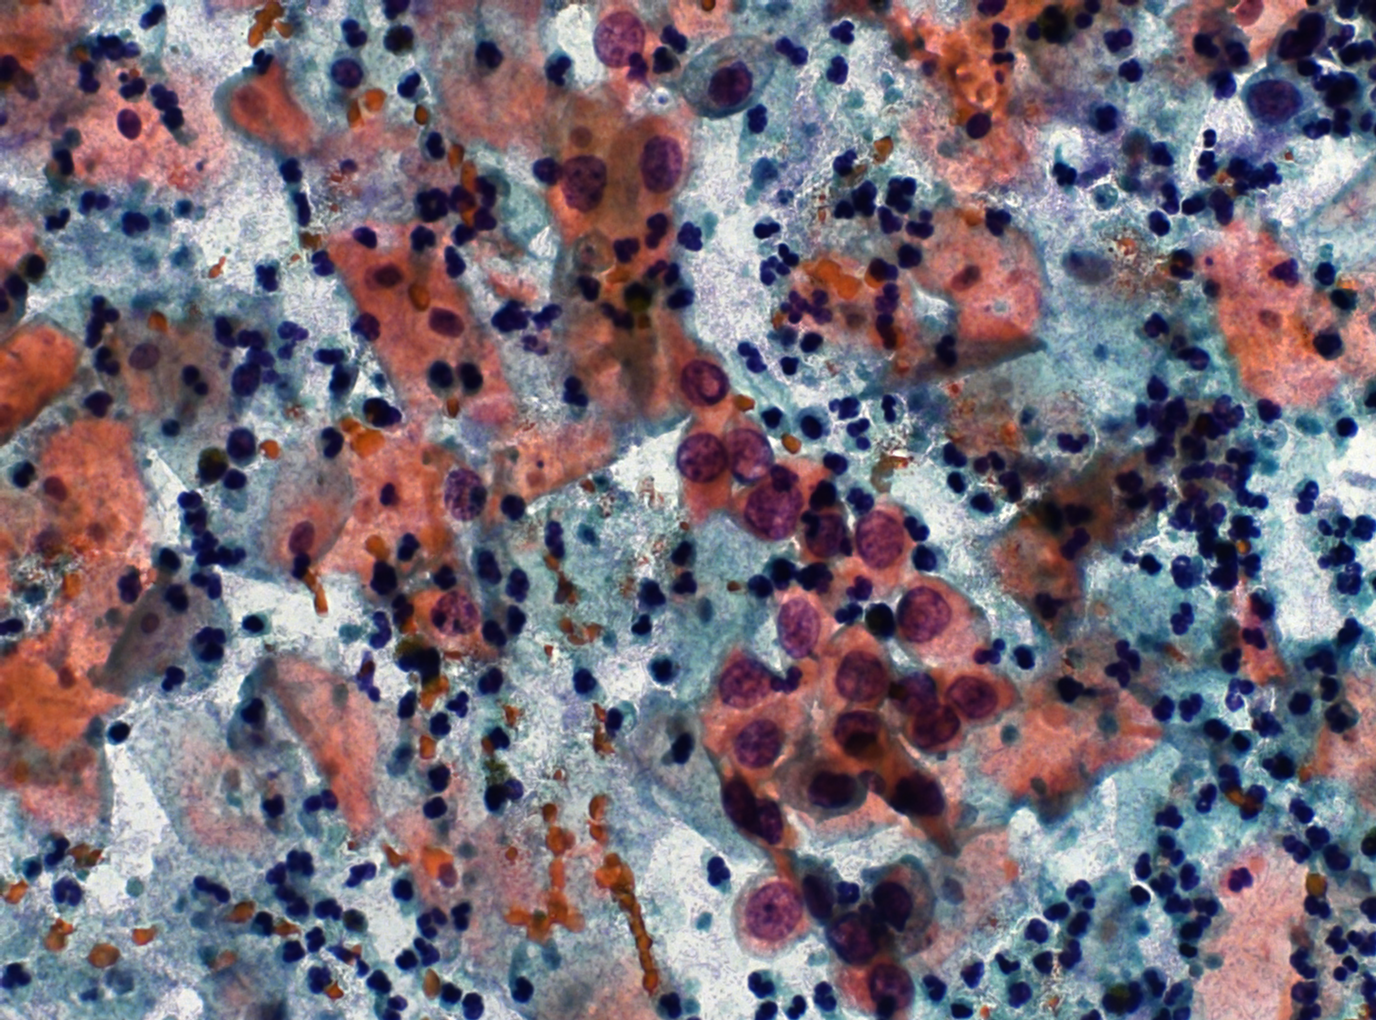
Pap test, conventional preparation, light microscopy.
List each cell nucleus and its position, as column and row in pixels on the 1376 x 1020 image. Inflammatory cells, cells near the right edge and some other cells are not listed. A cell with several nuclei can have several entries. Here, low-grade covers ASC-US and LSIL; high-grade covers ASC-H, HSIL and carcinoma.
High-grade (ASC-H or worse): column 619, row 38; column 733, row 84; column 669, row 164; column 588, row 180; column 707, row 387; column 747, row 455; column 699, row 459; column 464, row 490; column 773, row 494; column 834, row 536; column 884, row 549; column 923, row 611; column 456, row 615; column 801, row 626; column 860, row 677; column 740, row 686; column 921, row 697; column 972, row 698; column 938, row 724; column 759, row 737; column 864, row 745; column 837, row 788; column 926, row 793; column 734, row 802; column 768, row 815; column 896, row 902; column 774, row 919; column 854, row 937
Negative for intraepithelial lesion or malignancy (NILM): column 491, row 54; column 345, row 75; column 1107, row 111; column 123, row 120; column 974, row 120; column 440, row 321; column 144, row 351; column 303, row 533; column 153, row 623
Listed nuclei by grade: 28 high-grade and 9 NILM.
Most severe finding listed: high-grade (ASC-H or worse).